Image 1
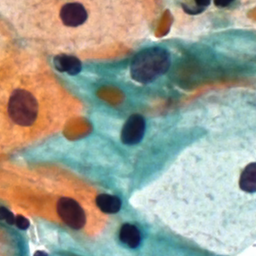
Conventional Pap smear, Papanicolaou stain, 40x objective.
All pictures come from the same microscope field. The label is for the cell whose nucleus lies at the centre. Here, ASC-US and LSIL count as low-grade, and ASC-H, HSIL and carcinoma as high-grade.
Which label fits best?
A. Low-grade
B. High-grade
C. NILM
C. NILM
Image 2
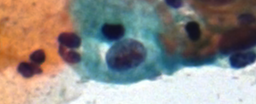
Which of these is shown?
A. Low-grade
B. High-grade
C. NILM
C. NILM